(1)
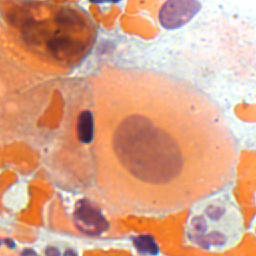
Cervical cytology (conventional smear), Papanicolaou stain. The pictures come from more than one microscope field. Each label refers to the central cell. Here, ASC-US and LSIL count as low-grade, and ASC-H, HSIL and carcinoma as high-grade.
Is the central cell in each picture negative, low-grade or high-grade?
Read as atypical or low-grade squamous change (ASC-US or LSIL).
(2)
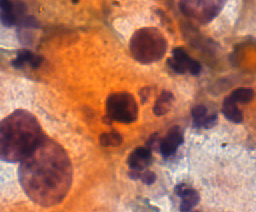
Read as NILM.
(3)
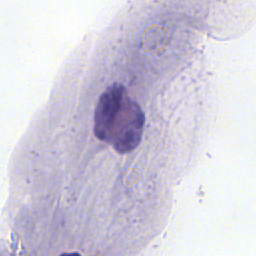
Interpretation: atypical or low-grade squamous change (ASC-US or LSIL).
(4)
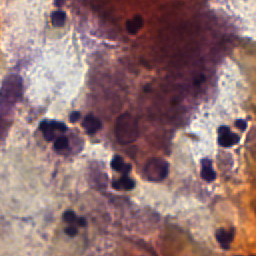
Classified as NILM.